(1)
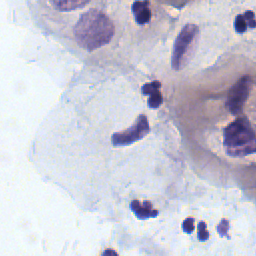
Papanicolaou-stained cervical smear at high power.
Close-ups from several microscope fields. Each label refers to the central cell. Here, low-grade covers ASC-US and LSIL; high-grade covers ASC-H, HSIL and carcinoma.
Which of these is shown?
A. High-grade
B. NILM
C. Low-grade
B. NILM
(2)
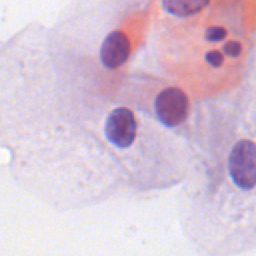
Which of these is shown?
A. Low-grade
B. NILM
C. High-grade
B. NILM
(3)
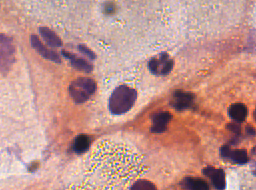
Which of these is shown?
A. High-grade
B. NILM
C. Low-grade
B. NILM